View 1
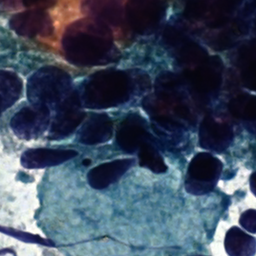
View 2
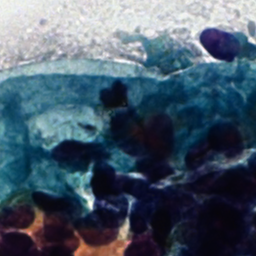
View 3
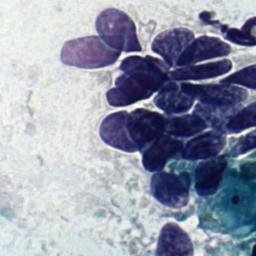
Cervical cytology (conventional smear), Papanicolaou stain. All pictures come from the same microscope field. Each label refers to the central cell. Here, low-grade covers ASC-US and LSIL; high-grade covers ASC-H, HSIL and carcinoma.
View 1: high-grade squamous abnormality (ASC-H, HSIL or carcinoma)
View 2: high-grade squamous abnormality (ASC-H, HSIL or carcinoma)
View 3: high-grade squamous abnormality (ASC-H, HSIL or carcinoma)